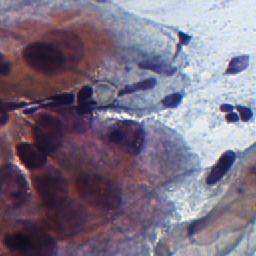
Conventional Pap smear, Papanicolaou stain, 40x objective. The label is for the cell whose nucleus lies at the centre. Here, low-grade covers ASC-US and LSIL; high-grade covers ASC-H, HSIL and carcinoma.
{"grade": "NILM"}